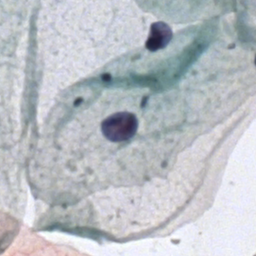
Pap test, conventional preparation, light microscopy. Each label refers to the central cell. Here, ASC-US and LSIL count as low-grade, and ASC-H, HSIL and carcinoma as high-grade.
{"grade": "NILM"}